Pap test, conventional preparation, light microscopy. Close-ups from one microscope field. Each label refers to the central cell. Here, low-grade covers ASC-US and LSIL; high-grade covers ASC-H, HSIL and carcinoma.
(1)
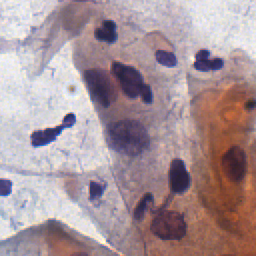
Negative (NILM).
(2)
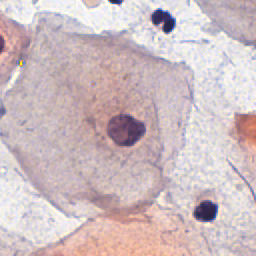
Classified as negative (NILM).
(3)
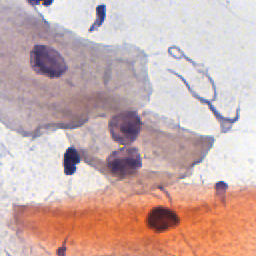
Negative (NILM).